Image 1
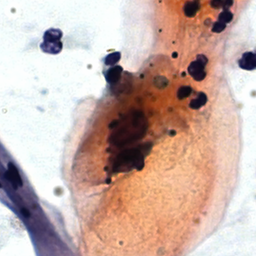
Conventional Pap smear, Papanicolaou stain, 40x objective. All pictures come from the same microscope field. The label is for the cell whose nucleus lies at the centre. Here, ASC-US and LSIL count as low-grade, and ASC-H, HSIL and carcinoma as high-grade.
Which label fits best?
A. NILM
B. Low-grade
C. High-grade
B. Low-grade
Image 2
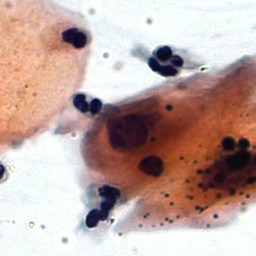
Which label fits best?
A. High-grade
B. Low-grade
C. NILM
B. Low-grade